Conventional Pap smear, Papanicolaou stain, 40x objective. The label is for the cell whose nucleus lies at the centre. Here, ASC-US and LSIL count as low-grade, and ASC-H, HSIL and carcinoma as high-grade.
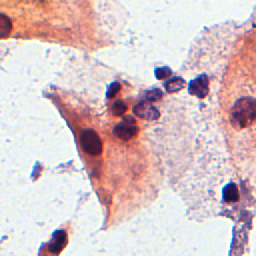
Read as NILM.